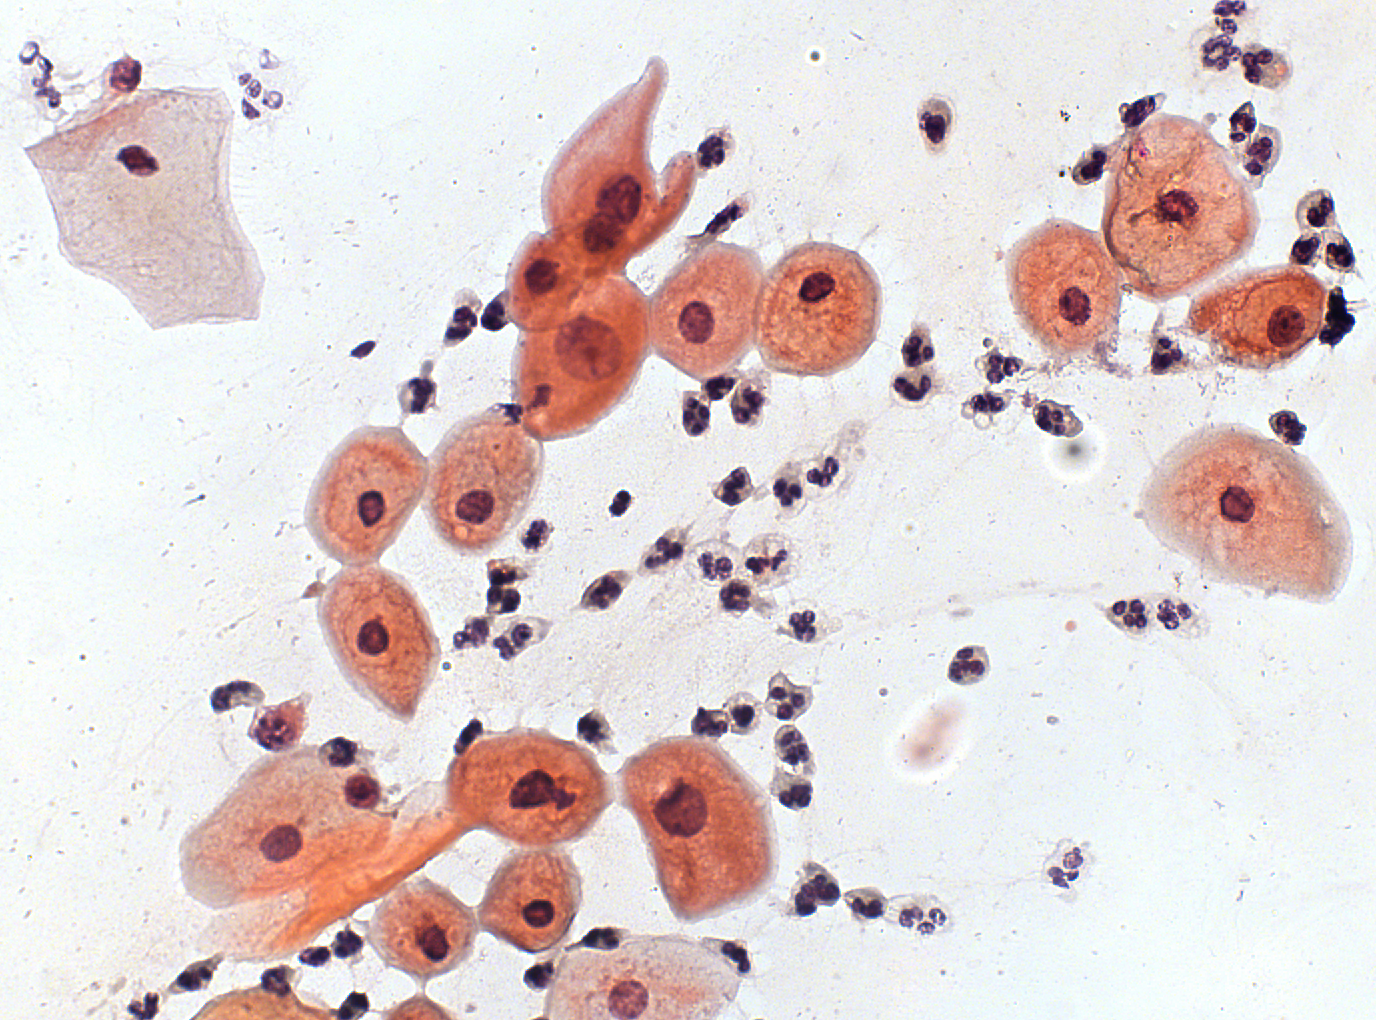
Conventional Pap smear, Papanicolaou stain, 40x objective.
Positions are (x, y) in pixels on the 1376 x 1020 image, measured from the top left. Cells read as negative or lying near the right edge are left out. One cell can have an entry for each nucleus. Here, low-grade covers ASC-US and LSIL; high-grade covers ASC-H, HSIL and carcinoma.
1. Low-grade: (627, 198)
2. Low-grade: (610, 233)
3. Low-grade: (549, 273)
4. Low-grade: (702, 320)
5. Low-grade: (580, 350)
6. Low-grade: (538, 788)
7. Low-grade: (690, 806)
Most severe finding listed: low-grade (ASC-US or LSIL).